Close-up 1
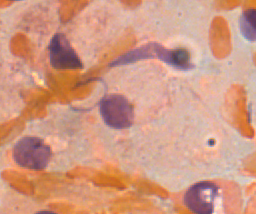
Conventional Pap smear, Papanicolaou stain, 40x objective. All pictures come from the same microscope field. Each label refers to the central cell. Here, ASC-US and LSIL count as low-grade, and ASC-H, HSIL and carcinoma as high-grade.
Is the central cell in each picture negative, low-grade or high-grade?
Interpretation: NILM.
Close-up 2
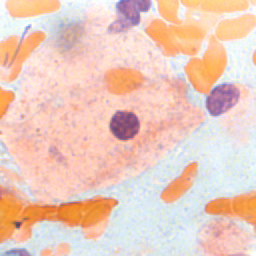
Classified as NILM.
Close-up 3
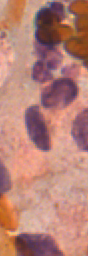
NILM.
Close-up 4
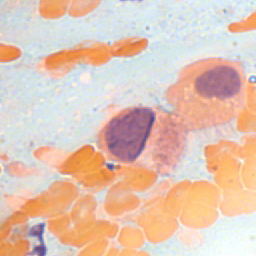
Interpretation: NILM.
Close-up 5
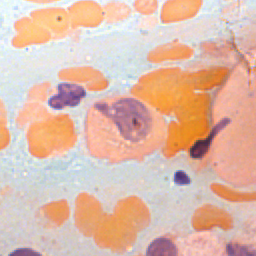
NILM.